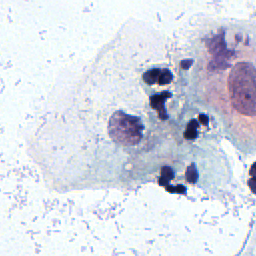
Papanicolaou-stained cervical smear at high power.
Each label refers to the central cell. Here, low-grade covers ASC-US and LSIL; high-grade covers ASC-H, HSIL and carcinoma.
Read as NILM.